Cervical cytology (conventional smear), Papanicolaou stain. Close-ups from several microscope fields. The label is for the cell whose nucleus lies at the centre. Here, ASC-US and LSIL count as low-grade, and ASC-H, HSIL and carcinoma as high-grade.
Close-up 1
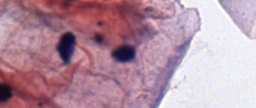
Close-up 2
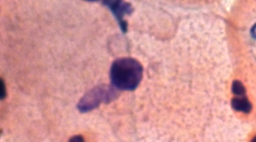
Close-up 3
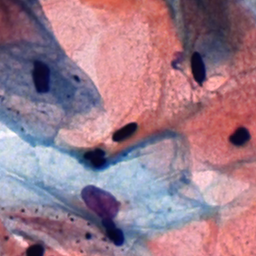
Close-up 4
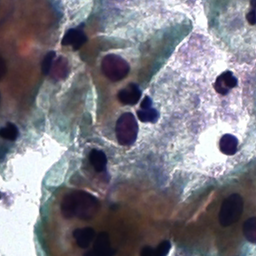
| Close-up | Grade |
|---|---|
| 1 | NILM |
| 2 | NILM |
| 3 | NILM |
| 4 | NILM |